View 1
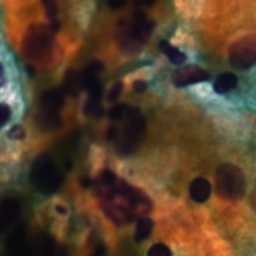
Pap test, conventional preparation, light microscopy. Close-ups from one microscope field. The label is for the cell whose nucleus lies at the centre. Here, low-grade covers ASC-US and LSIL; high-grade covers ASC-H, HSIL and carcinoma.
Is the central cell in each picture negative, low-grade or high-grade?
Low-grade (ASC-US or LSIL).
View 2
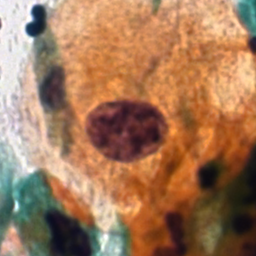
Classified as low-grade (ASC-US or LSIL).
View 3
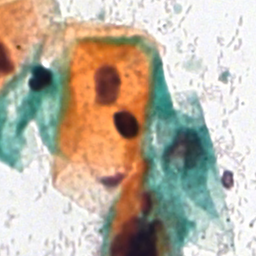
Interpretation: negative for intraepithelial lesion or malignancy (NILM).